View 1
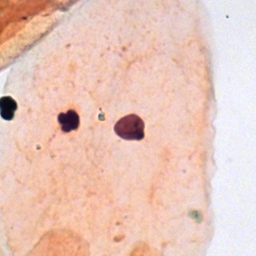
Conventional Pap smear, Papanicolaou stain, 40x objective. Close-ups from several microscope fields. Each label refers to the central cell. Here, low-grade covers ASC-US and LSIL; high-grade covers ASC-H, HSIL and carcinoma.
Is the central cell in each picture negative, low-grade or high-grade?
Read as negative (NILM).
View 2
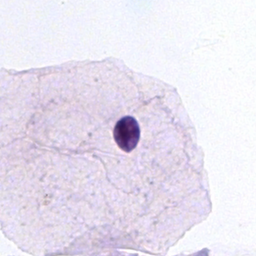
Seen here: negative (NILM).
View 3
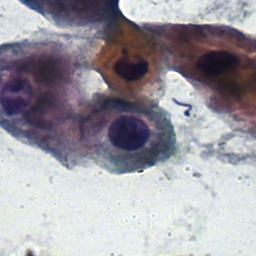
Atypical or low-grade squamous change (ASC-US or LSIL).
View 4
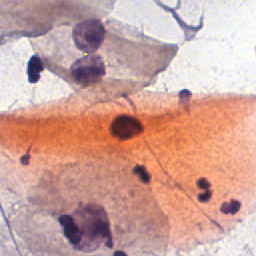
Interpretation: negative (NILM).
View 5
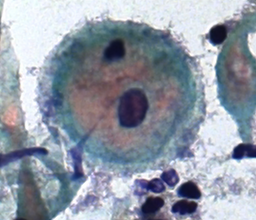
Negative (NILM).